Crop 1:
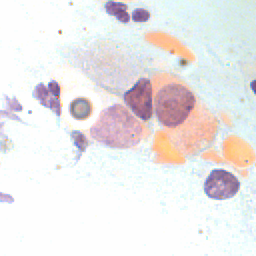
Conventional Pap smear, Papanicolaou stain, 40x objective.
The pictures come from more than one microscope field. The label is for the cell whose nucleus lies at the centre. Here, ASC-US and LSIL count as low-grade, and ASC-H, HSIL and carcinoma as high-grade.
{"grade": "NILM"}
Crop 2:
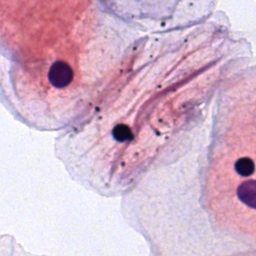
{"grade": "NILM"}
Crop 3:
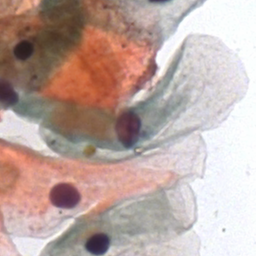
{"grade": "NILM"}
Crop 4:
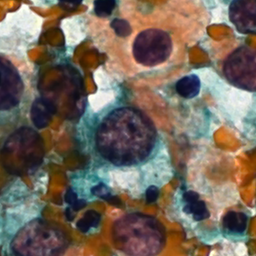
{"grade": "high-grade"}
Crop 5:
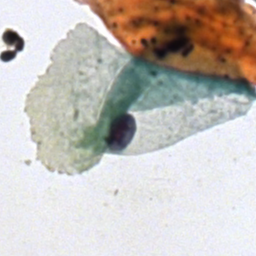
{"grade": "NILM"}